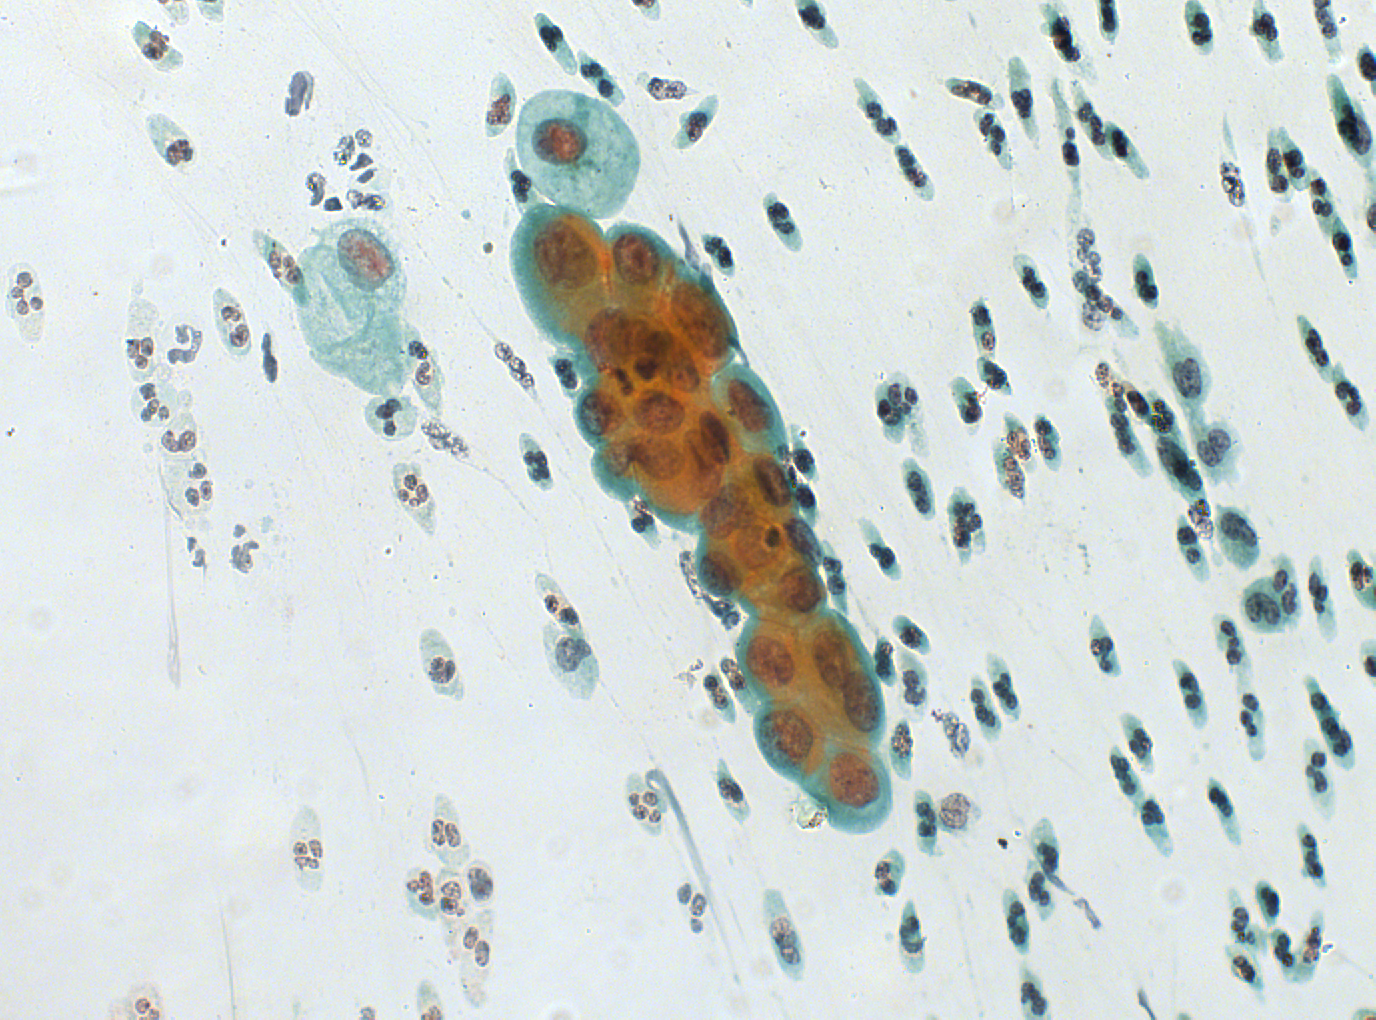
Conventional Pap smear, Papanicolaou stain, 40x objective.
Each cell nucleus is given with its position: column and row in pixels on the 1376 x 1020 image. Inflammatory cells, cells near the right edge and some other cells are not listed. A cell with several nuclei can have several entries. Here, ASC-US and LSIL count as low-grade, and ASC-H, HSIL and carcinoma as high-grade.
High-grade squamous abnormality (ASC-H, HSIL or carcinoma): column 564, row 250; column 693, row 319; column 612, row 335; column 670, row 357; column 717, row 435; column 765, row 665; column 835, row 672; column 855, row 696; column 782, row 740; column 850, row 783
Low-grade (ASC-US or LSIL): column 362, row 259
Negative for intraepithelial lesion or malignancy (NILM): column 563, row 139; column 639, row 250; column 662, row 410; column 587, row 415; column 614, row 451; column 664, row 460; column 782, row 482; column 722, row 510; column 804, row 540; column 755, row 543; column 720, row 577; column 804, row 583
Highest grade among these cells: high-grade (ASC-H or worse).